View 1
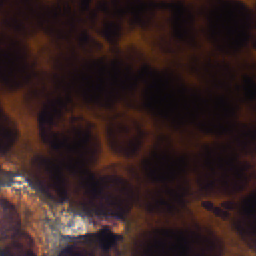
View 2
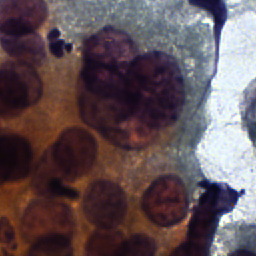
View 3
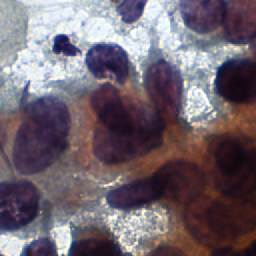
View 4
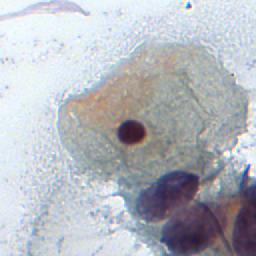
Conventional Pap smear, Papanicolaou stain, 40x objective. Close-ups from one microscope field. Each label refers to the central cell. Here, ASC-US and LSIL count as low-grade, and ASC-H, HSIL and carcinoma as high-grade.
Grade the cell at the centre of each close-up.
View 1: high-grade (ASC-H or worse)
View 2: high-grade (ASC-H or worse)
View 3: high-grade (ASC-H or worse)
View 4: negative (NILM)